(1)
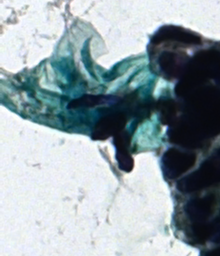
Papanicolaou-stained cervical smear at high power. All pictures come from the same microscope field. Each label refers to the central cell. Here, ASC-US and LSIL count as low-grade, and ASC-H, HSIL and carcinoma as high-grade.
Interpretation: high-grade range, ASC-H to squamous cell carcinoma.
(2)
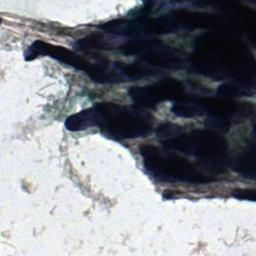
High-grade range, ASC-H to squamous cell carcinoma.
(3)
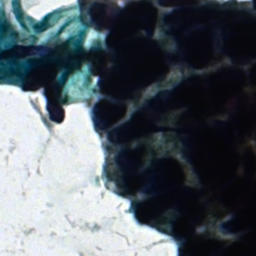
High-grade range, ASC-H to squamous cell carcinoma.
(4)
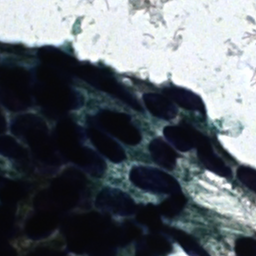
Interpretation: high-grade range, ASC-H to squamous cell carcinoma.
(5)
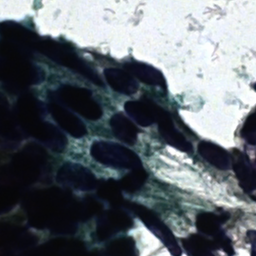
Read as high-grade range, ASC-H to squamous cell carcinoma.
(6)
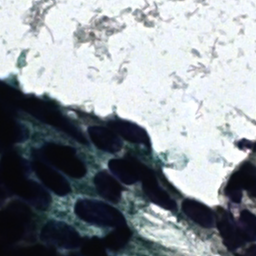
Read as high-grade range, ASC-H to squamous cell carcinoma.
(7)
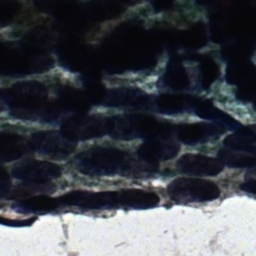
Read as high-grade range, ASC-H to squamous cell carcinoma.
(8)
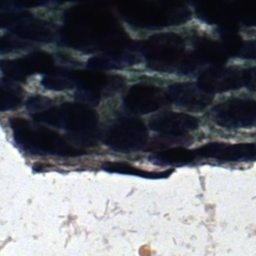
Interpretation: high-grade range, ASC-H to squamous cell carcinoma.